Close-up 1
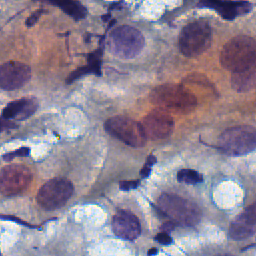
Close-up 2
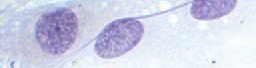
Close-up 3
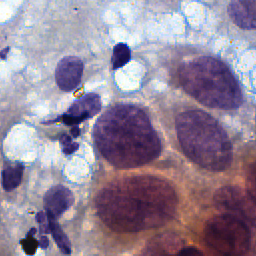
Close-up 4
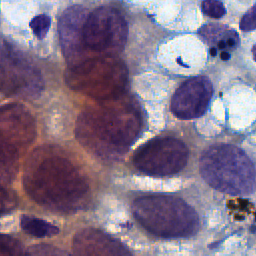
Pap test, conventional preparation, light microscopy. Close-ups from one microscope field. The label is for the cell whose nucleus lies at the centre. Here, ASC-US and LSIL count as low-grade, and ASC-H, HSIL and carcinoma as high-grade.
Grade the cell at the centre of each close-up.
Close-up 1: negative for intraepithelial lesion or malignancy (NILM)
Close-up 2: negative for intraepithelial lesion or malignancy (NILM)
Close-up 3: high-grade
Close-up 4: high-grade